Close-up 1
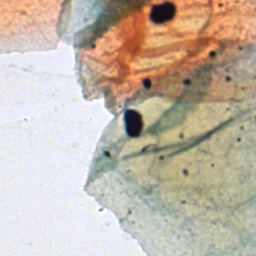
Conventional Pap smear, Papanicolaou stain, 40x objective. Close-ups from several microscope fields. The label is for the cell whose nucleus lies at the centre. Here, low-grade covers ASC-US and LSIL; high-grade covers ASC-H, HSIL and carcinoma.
Read as negative for intraepithelial lesion or malignancy (NILM).
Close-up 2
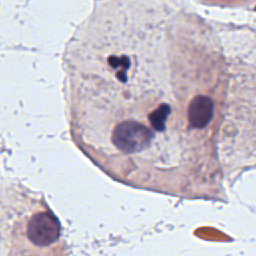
Classified as negative for intraepithelial lesion or malignancy (NILM).
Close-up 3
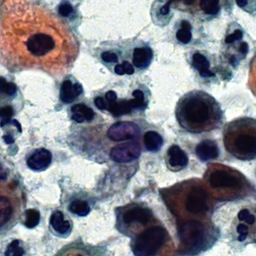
High-grade.